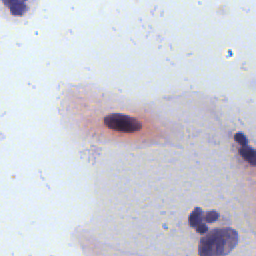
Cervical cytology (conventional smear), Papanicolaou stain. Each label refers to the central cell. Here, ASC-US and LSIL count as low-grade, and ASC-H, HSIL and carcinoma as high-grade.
{"grade": "NILM"}